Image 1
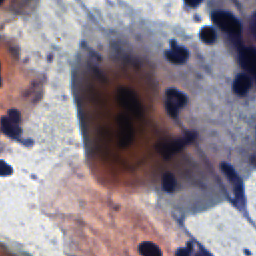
Pap test, conventional preparation, light microscopy.
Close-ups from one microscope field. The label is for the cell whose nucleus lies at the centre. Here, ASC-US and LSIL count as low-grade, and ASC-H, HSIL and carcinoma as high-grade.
Classified as NILM.
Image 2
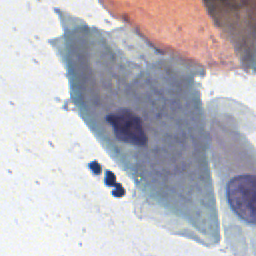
Interpretation: NILM.
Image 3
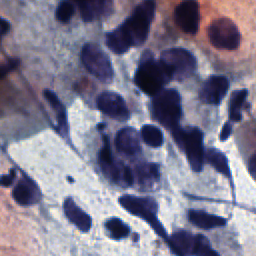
NILM.
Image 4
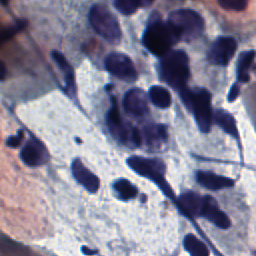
NILM.
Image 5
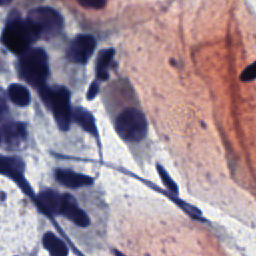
Interpretation: NILM.
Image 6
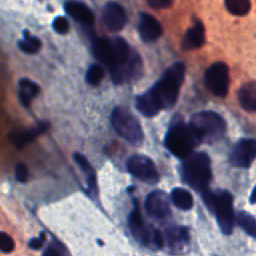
Read as NILM.